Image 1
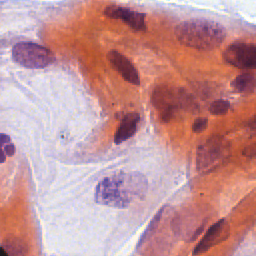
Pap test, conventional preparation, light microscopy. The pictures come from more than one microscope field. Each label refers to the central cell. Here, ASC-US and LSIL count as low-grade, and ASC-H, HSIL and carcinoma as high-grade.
Grade: low-grade (ASC-US or LSIL)
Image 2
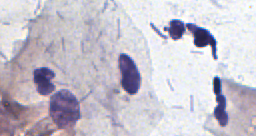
Grade: NILM
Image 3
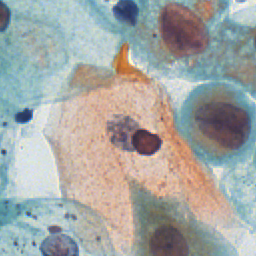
Grade: NILM